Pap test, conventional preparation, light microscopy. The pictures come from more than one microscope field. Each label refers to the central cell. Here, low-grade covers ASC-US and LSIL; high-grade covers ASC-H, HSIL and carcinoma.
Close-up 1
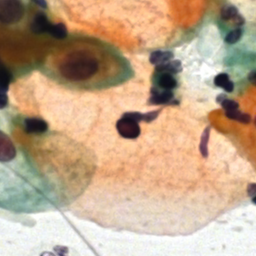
Grade: negative (NILM)
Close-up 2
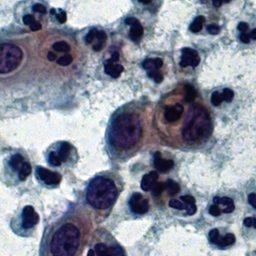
Grade: high-grade (ASC-H or worse)
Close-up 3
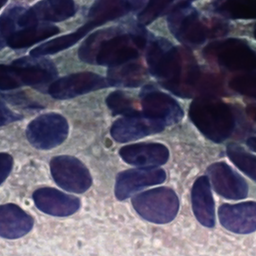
Grade: high-grade (ASC-H or worse)
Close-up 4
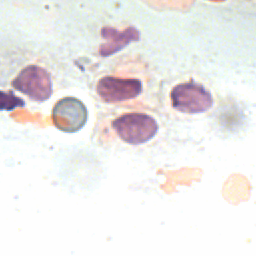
Grade: negative (NILM)
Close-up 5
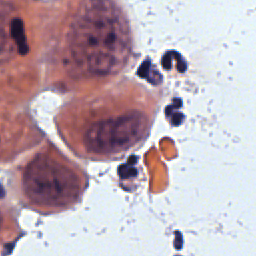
Grade: high-grade (ASC-H or worse)
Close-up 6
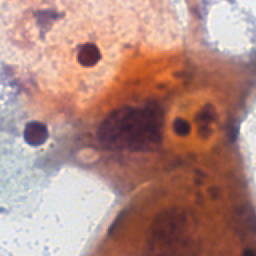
Grade: atypical or low-grade squamous change (ASC-US or LSIL)